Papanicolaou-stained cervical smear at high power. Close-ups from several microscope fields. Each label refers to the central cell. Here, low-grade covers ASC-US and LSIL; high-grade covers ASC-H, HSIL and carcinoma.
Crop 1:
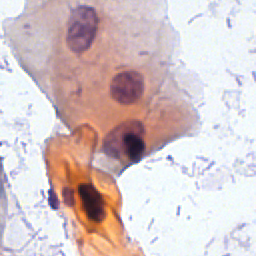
Grade: negative (NILM)
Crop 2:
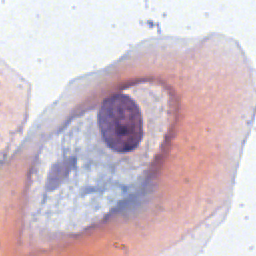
Grade: atypical or low-grade squamous change (ASC-US or LSIL)